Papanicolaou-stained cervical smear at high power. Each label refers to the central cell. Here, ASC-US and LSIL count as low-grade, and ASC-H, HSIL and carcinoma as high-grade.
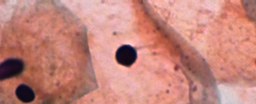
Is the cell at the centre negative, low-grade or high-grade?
Negative (NILM).